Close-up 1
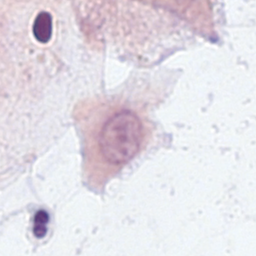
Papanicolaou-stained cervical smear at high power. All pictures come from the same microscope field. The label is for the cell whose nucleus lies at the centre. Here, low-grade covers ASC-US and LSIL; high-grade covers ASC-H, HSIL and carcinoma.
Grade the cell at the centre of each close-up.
Read as negative (NILM).
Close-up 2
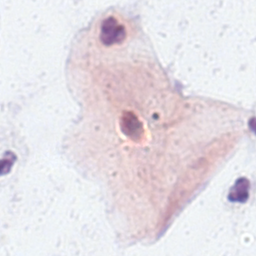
Negative (NILM).
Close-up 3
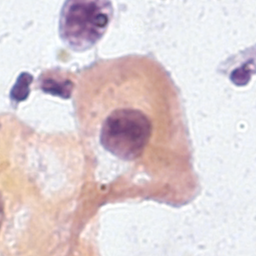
Low-grade.